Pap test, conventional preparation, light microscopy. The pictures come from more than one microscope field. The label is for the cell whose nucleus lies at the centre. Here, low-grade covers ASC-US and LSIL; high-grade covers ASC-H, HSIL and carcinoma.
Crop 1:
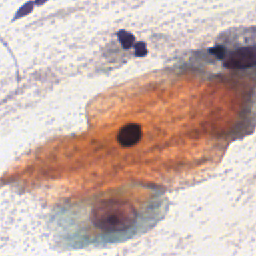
Interpretation: NILM.
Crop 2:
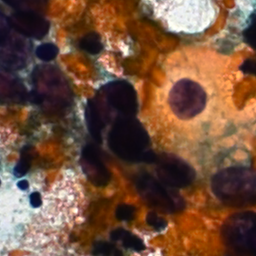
Seen here: high-grade (ASC-H or worse).